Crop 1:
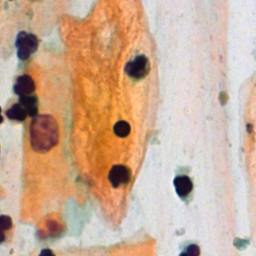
Papanicolaou-stained cervical smear at high power.
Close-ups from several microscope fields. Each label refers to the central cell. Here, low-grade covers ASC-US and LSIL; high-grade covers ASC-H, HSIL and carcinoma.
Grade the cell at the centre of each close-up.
Seen here: negative (NILM).
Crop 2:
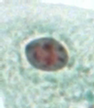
Interpretation: negative (NILM).
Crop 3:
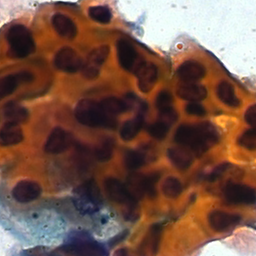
Low-grade range, ASC-US to LSIL.
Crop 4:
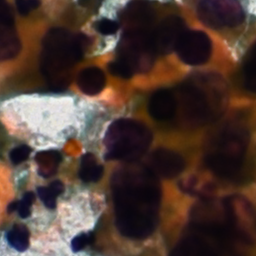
High-grade range, ASC-H to squamous cell carcinoma.
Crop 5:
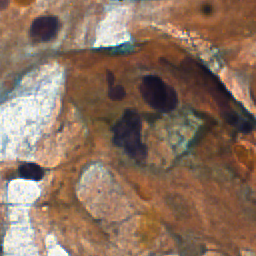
Read as low-grade range, ASC-US to LSIL.
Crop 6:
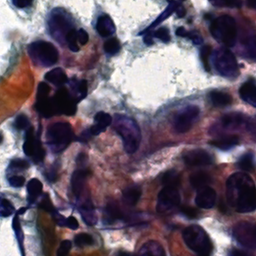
Seen here: high-grade range, ASC-H to squamous cell carcinoma.